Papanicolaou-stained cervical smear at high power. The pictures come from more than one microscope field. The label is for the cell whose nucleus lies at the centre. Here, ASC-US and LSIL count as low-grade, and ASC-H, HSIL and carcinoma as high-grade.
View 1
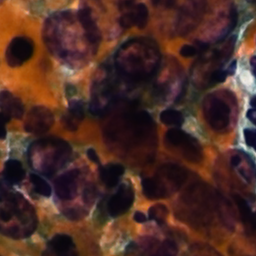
Seen here: high-grade (ASC-H or worse).
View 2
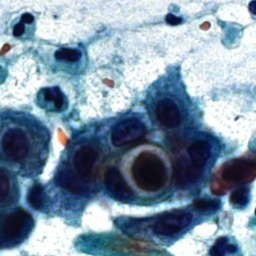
Seen here: high-grade (ASC-H or worse).
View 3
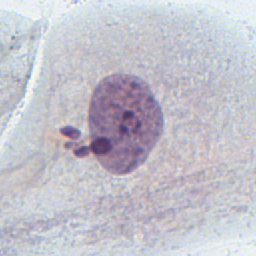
Seen here: low-grade.
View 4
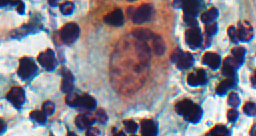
Classified as NILM.